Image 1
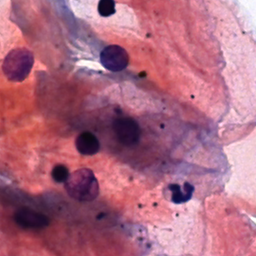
Cervical cytology (conventional smear), Papanicolaou stain.
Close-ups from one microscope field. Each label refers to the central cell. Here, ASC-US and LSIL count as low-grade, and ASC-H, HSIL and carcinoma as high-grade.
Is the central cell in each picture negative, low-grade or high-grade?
NILM.
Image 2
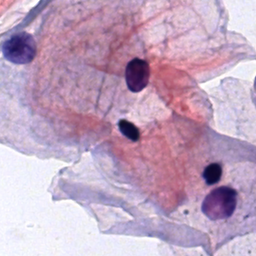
Read as NILM.
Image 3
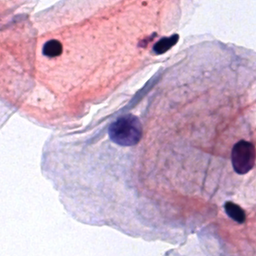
Read as NILM.
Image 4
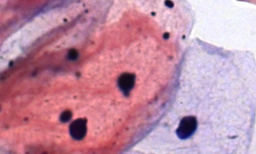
Read as NILM.